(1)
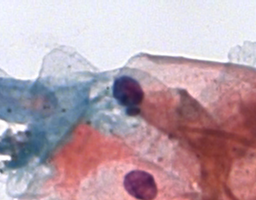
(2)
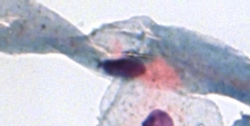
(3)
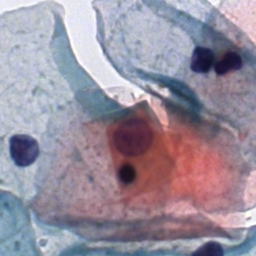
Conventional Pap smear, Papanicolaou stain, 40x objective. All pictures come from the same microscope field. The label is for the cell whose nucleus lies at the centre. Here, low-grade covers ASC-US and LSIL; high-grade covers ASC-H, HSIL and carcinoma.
Image 1: negative (NILM)
Image 2: negative (NILM)
Image 3: negative (NILM)